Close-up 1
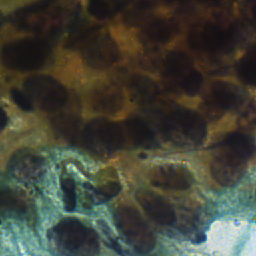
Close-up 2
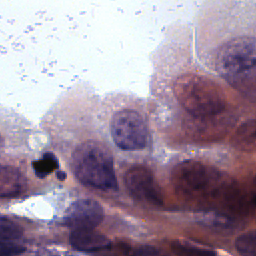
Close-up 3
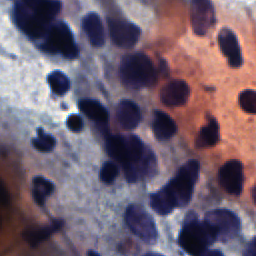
Pap test, conventional preparation, light microscopy.
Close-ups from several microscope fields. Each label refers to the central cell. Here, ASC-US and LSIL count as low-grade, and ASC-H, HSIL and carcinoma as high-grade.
Close-up 1: high-grade squamous abnormality (ASC-H, HSIL or carcinoma)
Close-up 2: high-grade squamous abnormality (ASC-H, HSIL or carcinoma)
Close-up 3: NILM